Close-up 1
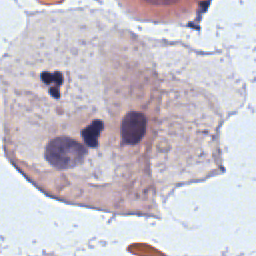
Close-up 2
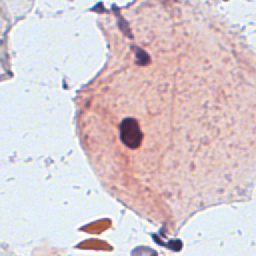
Papanicolaou-stained cervical smear at high power.
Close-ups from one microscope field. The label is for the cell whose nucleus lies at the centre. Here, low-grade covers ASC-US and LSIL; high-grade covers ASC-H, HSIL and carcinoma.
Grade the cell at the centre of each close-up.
Close-up 1: negative for intraepithelial lesion or malignancy (NILM)
Close-up 2: negative for intraepithelial lesion or malignancy (NILM)